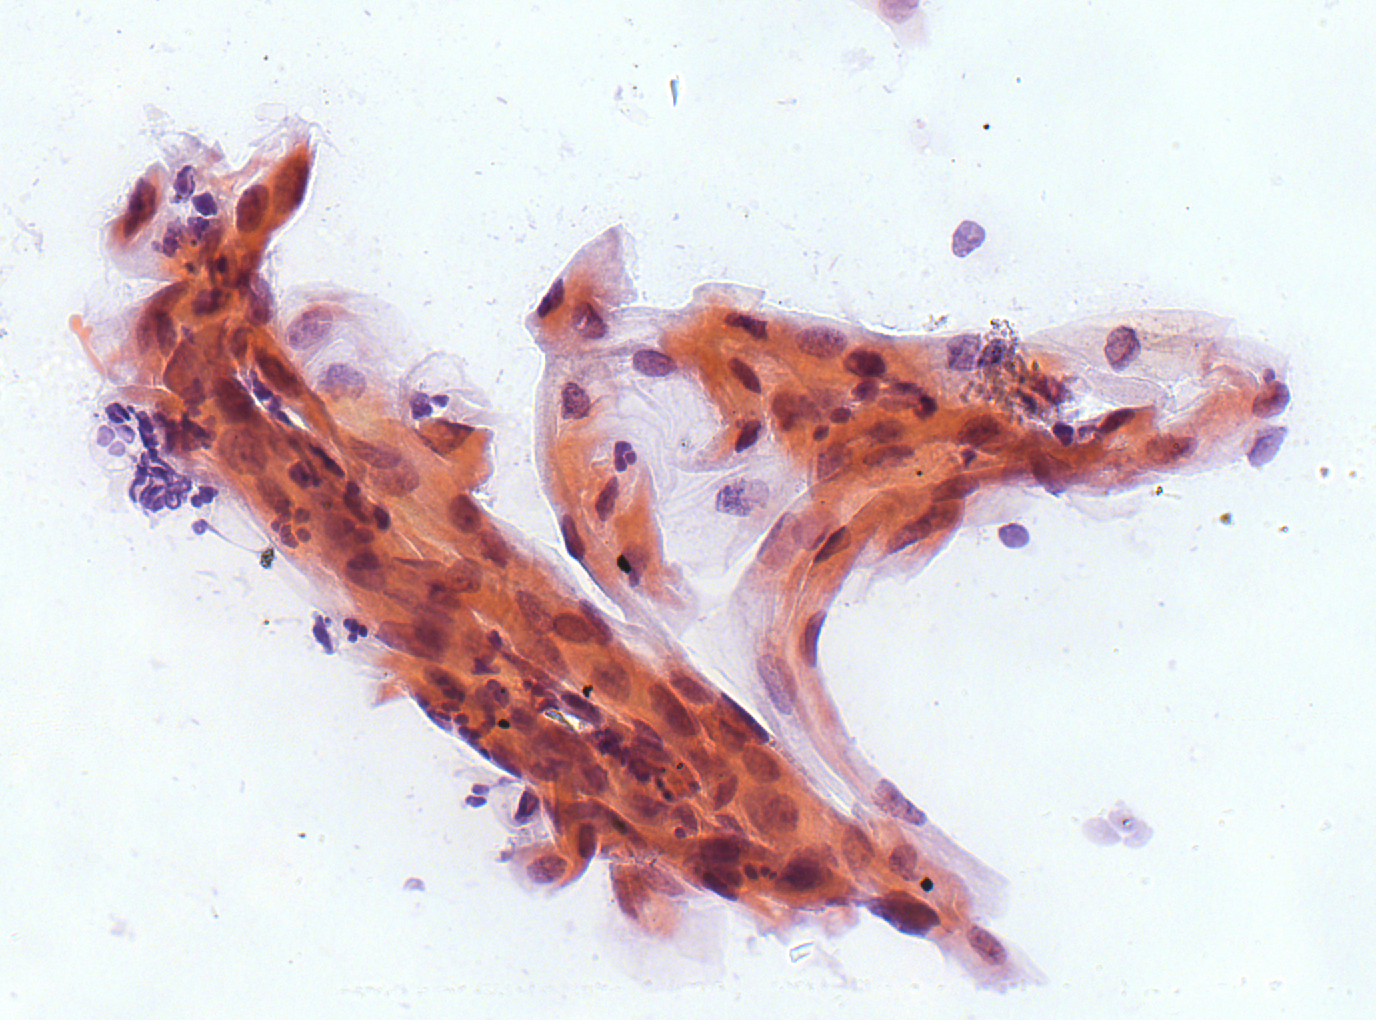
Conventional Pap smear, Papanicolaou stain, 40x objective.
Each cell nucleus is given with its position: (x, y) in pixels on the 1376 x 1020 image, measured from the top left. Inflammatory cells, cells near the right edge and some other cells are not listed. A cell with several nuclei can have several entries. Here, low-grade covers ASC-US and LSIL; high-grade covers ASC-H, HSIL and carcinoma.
Atypical or low-grade squamous change (ASC-US or LSIL): (187, 178); (282, 192); (148, 202); (259, 205); (179, 288); (558, 293); (259, 303); (204, 304); (587, 317); (758, 321); (145, 325); (310, 326); (158, 329); (822, 343); (1112, 345); (653, 356); (862, 357); (179, 367); (274, 371); (747, 376); (343, 384); (232, 389); (579, 391); (900, 398); (799, 400); (1119, 412); (984, 422); (890, 427); (455, 434); (749, 436); (245, 442); (1263, 444); (1183, 445); (367, 449); (898, 450); (839, 457); (1055, 468); (399, 472); (963, 487); (609, 493); (273, 497); (470, 514); (342, 524); (809, 531); (918, 533); (782, 536); (497, 541); (573, 551); (640, 565); (367, 574); (463, 574); (569, 621); (808, 630); (413, 640); (539, 660); (783, 677); (613, 680); (448, 684); (693, 689); (498, 692); (684, 707); (533, 724); (727, 734); (568, 747); (765, 761); (654, 804); (779, 809); (899, 809); (610, 811); (585, 846); (858, 851); (907, 862); (549, 864); (722, 866); (810, 867); (908, 914); (973, 932)
Listed nuclei by grade: 77 low-grade.
Highest grade among these cells: atypical or low-grade squamous change (ASC-US or LSIL).